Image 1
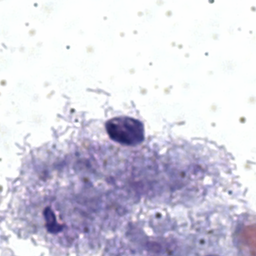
Cervical cytology (conventional smear), Papanicolaou stain.
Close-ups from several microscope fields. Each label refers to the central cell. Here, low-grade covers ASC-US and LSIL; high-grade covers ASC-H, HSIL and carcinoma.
Interpretation: negative (NILM).
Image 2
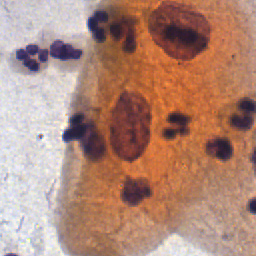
Seen here: low-grade (ASC-US or LSIL).
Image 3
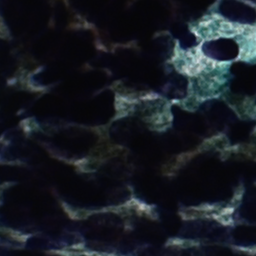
Seen here: high-grade squamous abnormality (ASC-H, HSIL or carcinoma).
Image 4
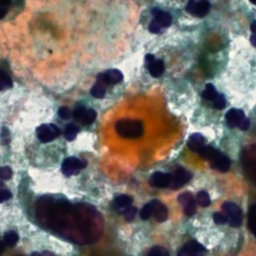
Read as negative (NILM).
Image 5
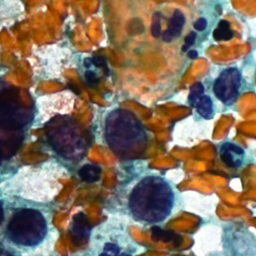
Classified as high-grade squamous abnormality (ASC-H, HSIL or carcinoma).